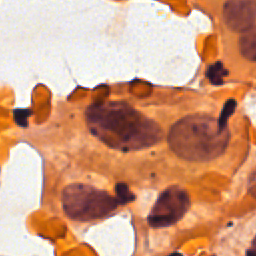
Pap test, conventional preparation, light microscopy.
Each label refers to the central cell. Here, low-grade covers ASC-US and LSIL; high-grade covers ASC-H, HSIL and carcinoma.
Grade: low-grade range, ASC-US to LSIL